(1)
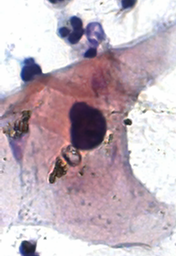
Conventional Pap smear, Papanicolaou stain, 40x objective.
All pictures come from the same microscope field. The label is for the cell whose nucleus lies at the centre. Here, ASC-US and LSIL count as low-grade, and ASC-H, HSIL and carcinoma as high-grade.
{"grade": "low-grade"}
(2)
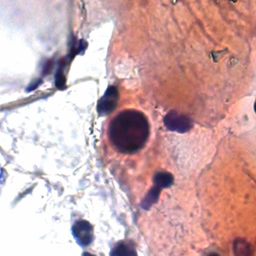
{"grade": "low-grade"}
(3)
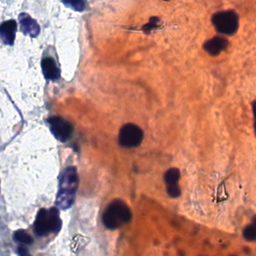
{"grade": "NILM"}
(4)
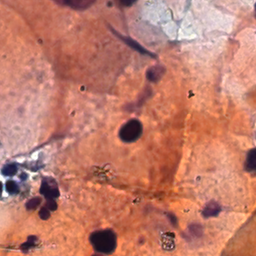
{"grade": "NILM"}